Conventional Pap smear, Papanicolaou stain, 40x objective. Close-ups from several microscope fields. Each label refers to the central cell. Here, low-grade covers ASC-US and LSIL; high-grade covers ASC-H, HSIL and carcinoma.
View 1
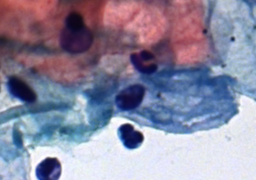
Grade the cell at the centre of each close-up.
Read as negative for intraepithelial lesion or malignancy (NILM).
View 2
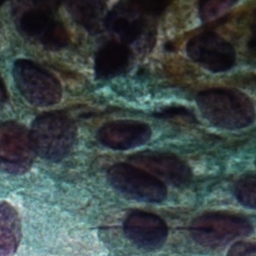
Classified as high-grade (ASC-H or worse).
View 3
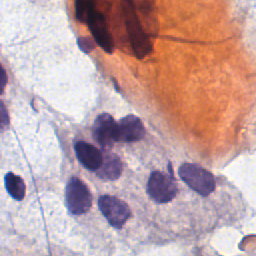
Classified as negative for intraepithelial lesion or malignancy (NILM).